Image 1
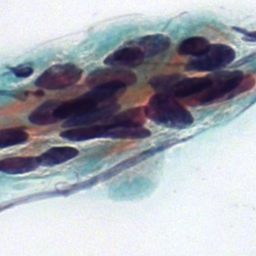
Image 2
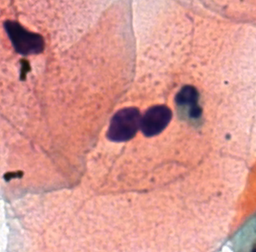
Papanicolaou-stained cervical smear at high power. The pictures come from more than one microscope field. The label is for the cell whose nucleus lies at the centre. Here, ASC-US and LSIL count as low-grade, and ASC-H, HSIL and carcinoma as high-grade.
Image 1: high-grade range, ASC-H to squamous cell carcinoma
Image 2: low-grade range, ASC-US to LSIL